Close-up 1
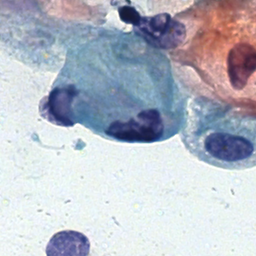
Pap test, conventional preparation, light microscopy.
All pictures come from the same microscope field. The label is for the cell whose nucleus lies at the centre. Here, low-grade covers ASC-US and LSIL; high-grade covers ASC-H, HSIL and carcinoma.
Low-grade.
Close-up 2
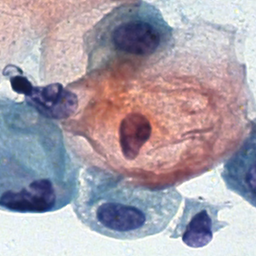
Read as low-grade.
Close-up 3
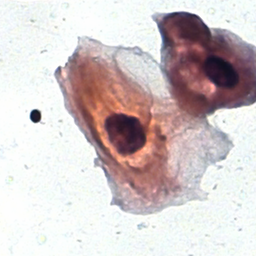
Low-grade.